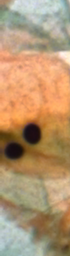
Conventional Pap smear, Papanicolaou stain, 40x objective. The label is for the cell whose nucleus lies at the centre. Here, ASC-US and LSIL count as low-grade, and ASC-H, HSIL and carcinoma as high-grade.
Negative (NILM).